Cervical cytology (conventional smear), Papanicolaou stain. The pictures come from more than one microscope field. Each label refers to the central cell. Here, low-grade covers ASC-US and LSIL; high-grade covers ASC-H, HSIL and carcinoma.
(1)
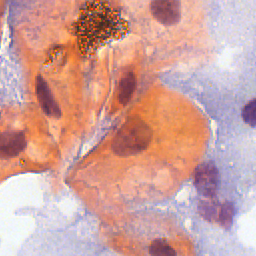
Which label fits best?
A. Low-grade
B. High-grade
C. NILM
C. NILM
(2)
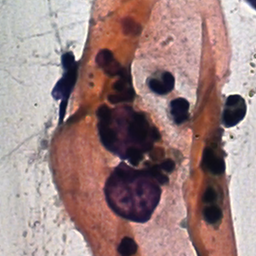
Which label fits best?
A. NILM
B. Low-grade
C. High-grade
B. Low-grade